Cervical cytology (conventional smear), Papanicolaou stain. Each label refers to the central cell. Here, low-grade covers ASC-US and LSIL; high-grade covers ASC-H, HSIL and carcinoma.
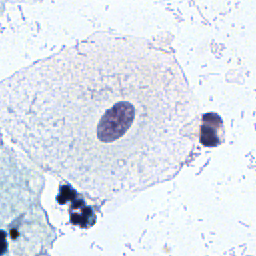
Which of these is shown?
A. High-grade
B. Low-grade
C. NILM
C. NILM